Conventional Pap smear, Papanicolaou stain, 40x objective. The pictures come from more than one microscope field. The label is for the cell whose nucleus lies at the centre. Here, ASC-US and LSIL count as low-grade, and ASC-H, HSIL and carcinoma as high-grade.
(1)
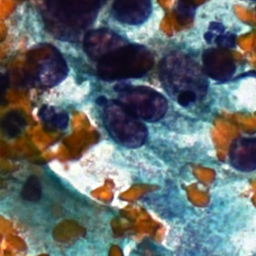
Seen here: high-grade.
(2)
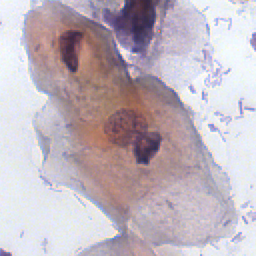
Classified as negative for intraepithelial lesion or malignancy (NILM).
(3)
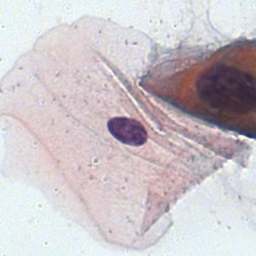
Seen here: negative for intraepithelial lesion or malignancy (NILM).
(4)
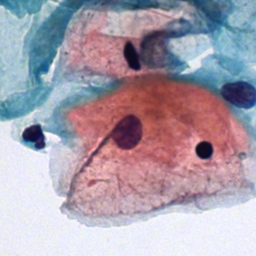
Classified as negative for intraepithelial lesion or malignancy (NILM).
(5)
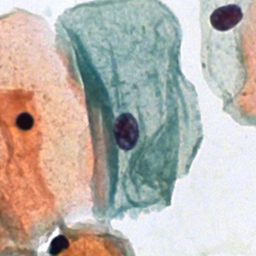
Seen here: negative for intraepithelial lesion or malignancy (NILM).
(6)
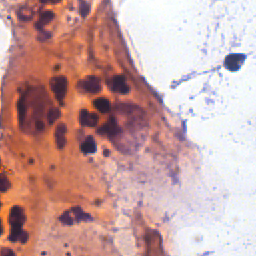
Classified as low-grade range, ASC-US to LSIL.
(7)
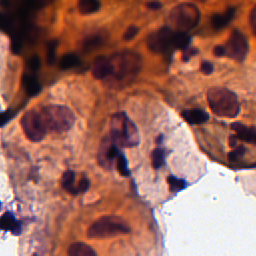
Negative for intraepithelial lesion or malignancy (NILM).
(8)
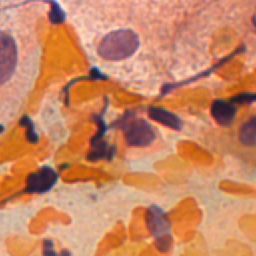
Negative for intraepithelial lesion or malignancy (NILM).